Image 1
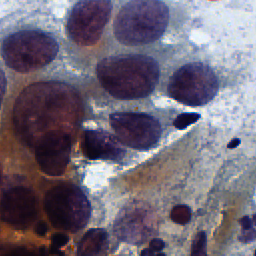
Cervical cytology (conventional smear), Papanicolaou stain.
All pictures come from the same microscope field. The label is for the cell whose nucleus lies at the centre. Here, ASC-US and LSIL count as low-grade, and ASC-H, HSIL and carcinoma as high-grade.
Read as high-grade range, ASC-H to squamous cell carcinoma.
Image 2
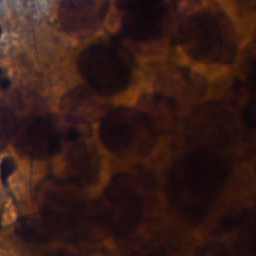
High-grade range, ASC-H to squamous cell carcinoma.
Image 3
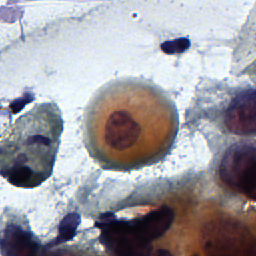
Read as NILM.
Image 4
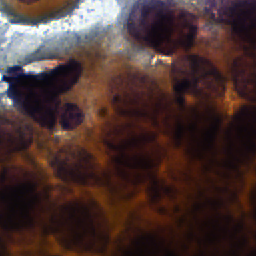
Read as high-grade range, ASC-H to squamous cell carcinoma.
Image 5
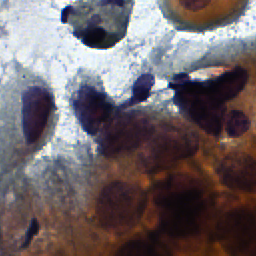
Classified as high-grade range, ASC-H to squamous cell carcinoma.
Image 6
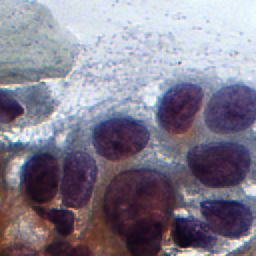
Seen here: high-grade range, ASC-H to squamous cell carcinoma.